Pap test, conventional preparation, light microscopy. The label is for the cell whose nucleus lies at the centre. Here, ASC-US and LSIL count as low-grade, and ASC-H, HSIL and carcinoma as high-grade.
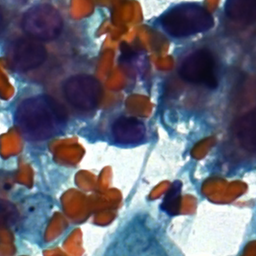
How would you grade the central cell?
Read as negative for intraepithelial lesion or malignancy (NILM).